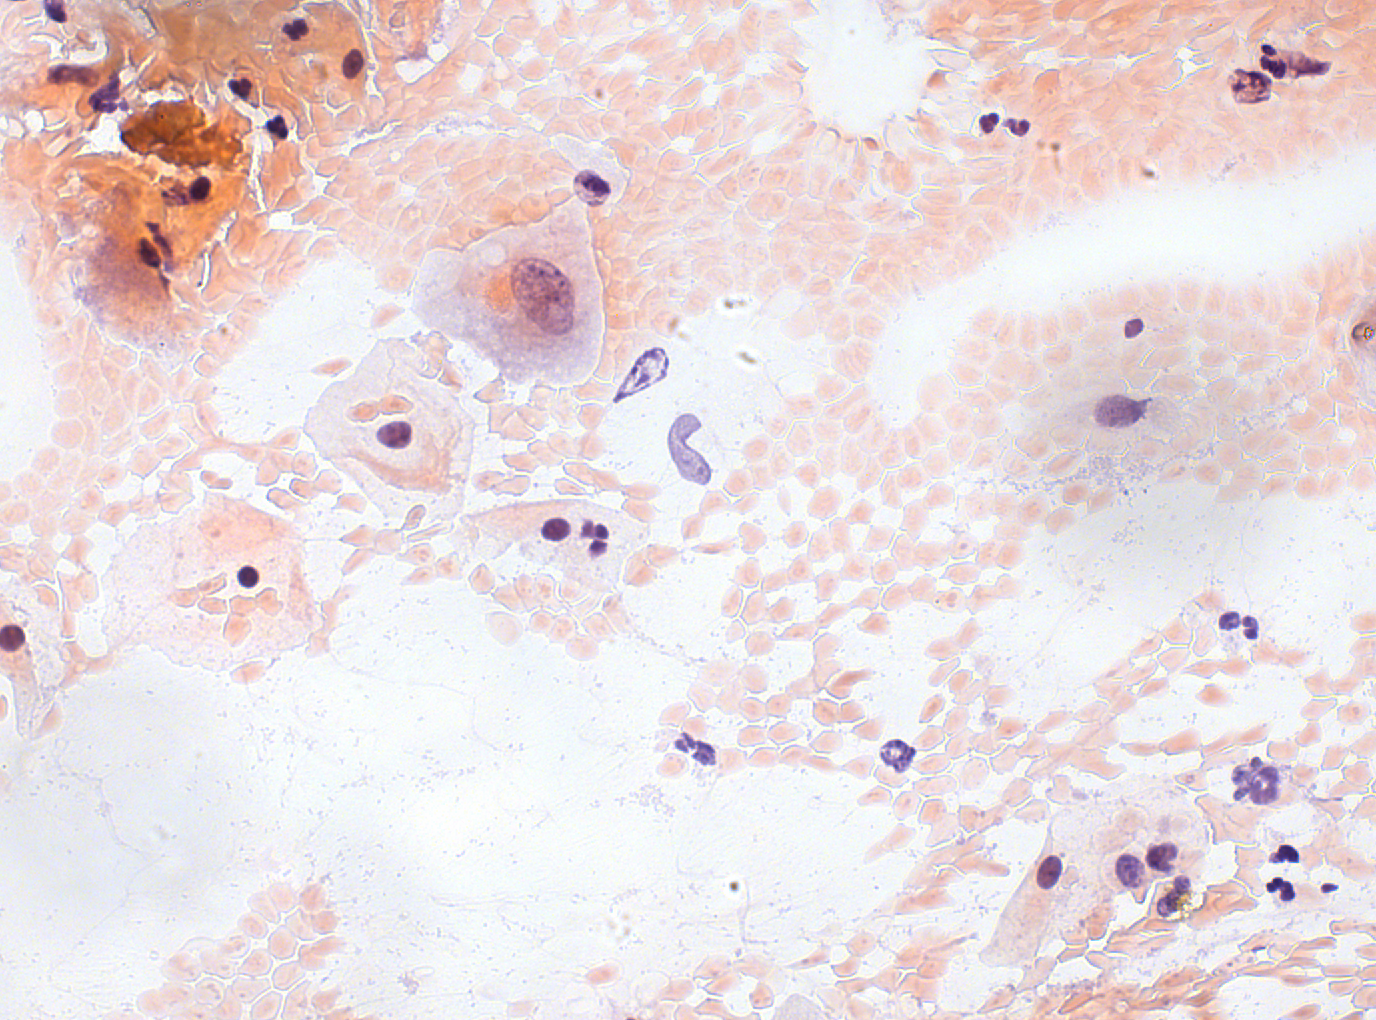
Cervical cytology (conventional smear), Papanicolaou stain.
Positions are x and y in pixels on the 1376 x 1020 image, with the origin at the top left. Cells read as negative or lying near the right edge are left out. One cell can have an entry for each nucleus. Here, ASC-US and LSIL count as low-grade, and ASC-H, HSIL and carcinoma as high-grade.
Low-grade range, ASC-US to LSIL at x=542, y=295
Highest grade among these cells: low-grade range, ASC-US to LSIL.